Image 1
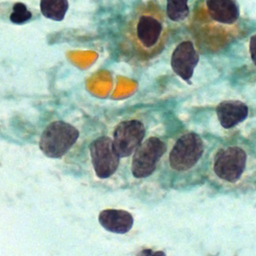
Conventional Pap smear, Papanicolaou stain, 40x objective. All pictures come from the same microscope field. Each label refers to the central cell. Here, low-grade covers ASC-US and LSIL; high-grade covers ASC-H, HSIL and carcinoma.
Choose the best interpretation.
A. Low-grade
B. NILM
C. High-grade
B. NILM
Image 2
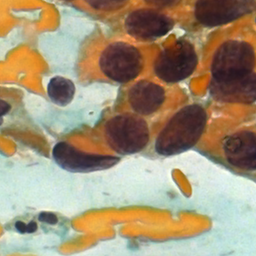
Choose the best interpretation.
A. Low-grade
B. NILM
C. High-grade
C. High-grade